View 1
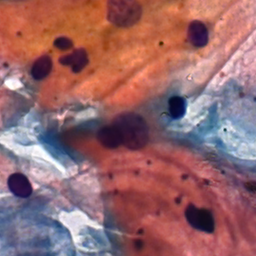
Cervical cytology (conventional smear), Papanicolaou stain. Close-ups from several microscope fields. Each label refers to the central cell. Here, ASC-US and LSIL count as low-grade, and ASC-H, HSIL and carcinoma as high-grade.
Grade: NILM
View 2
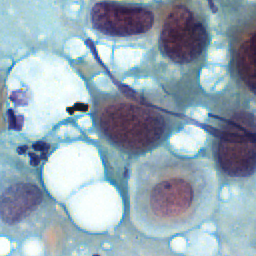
Grade: high-grade (ASC-H or worse)
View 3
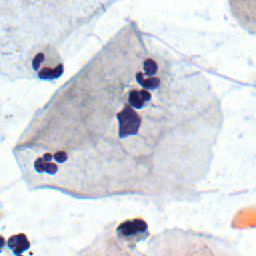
Grade: NILM
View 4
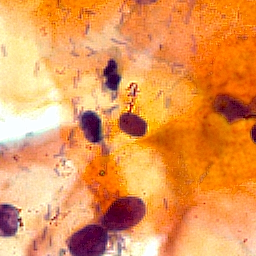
Grade: NILM